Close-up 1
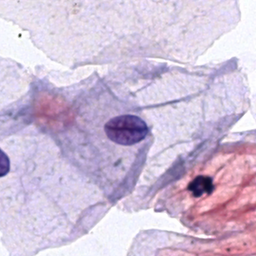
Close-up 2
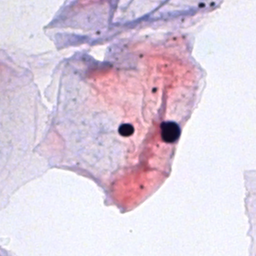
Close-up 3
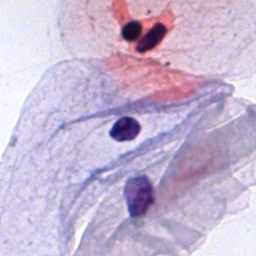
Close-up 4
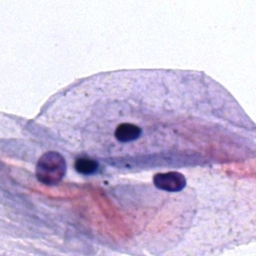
Pap test, conventional preparation, light microscopy.
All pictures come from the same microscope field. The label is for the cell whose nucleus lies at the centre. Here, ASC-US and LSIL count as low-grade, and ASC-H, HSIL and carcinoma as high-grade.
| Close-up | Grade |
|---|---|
| 1 | negative (NILM) |
| 2 | negative (NILM) |
| 3 | negative (NILM) |
| 4 | negative (NILM) |